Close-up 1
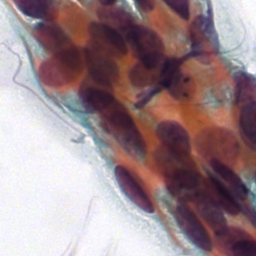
Pap test, conventional preparation, light microscopy.
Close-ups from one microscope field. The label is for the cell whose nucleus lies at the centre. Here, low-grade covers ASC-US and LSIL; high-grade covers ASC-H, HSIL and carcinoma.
{"grade": "high-grade"}
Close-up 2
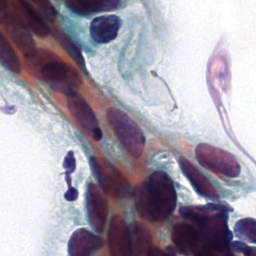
{"grade": "high-grade"}